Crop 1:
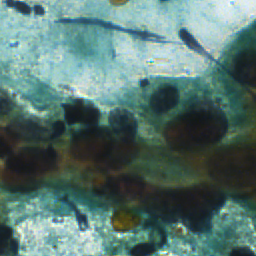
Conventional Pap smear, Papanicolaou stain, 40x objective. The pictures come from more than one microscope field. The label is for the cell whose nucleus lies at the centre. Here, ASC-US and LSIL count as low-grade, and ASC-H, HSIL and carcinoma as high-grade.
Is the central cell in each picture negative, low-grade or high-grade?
Read as high-grade.
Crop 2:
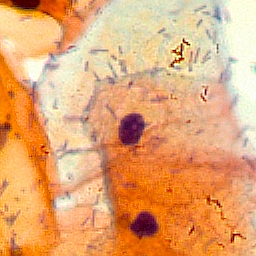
Read as NILM.
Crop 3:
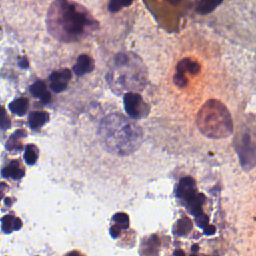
NILM.
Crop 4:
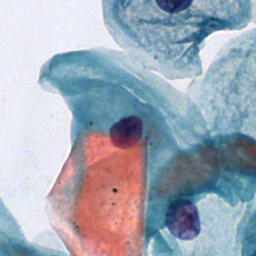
Classified as NILM.